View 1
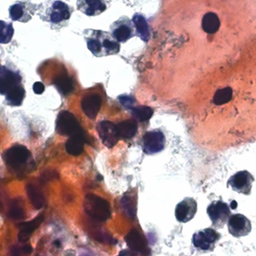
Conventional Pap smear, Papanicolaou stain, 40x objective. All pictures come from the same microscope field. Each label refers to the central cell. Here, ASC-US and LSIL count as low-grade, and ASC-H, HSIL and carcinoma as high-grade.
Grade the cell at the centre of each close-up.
Classified as high-grade range, ASC-H to squamous cell carcinoma.
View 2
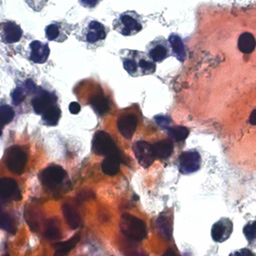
Interpretation: high-grade range, ASC-H to squamous cell carcinoma.
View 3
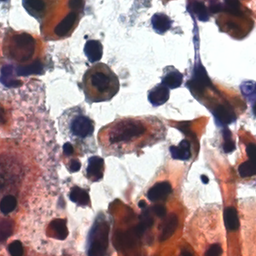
Seen here: high-grade range, ASC-H to squamous cell carcinoma.
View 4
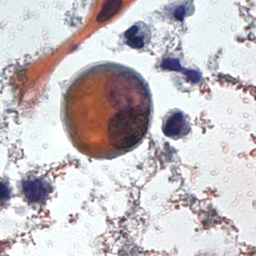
Low-grade (ASC-US or LSIL).
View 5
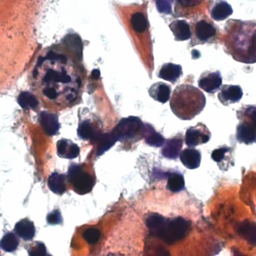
Interpretation: high-grade range, ASC-H to squamous cell carcinoma.
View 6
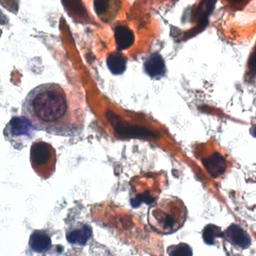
Read as high-grade range, ASC-H to squamous cell carcinoma.